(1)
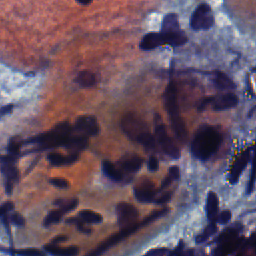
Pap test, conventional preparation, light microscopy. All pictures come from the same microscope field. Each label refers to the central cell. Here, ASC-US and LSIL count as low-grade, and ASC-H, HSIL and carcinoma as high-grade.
Negative (NILM).
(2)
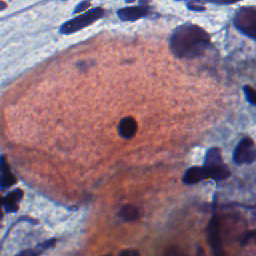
Classified as negative (NILM).
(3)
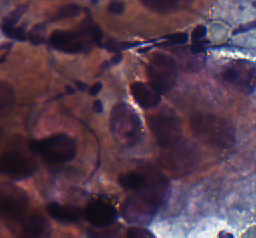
Classified as negative (NILM).
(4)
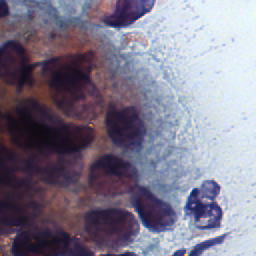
Classified as high-grade range, ASC-H to squamous cell carcinoma.